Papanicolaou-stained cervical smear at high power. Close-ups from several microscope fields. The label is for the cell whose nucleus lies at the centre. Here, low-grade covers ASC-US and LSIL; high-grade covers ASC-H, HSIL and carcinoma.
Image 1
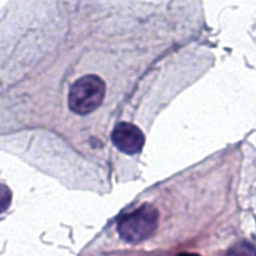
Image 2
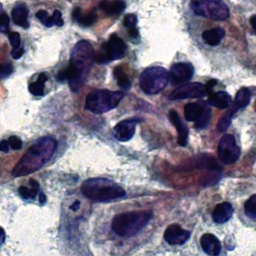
Image 1: negative (NILM)
Image 2: high-grade (ASC-H or worse)